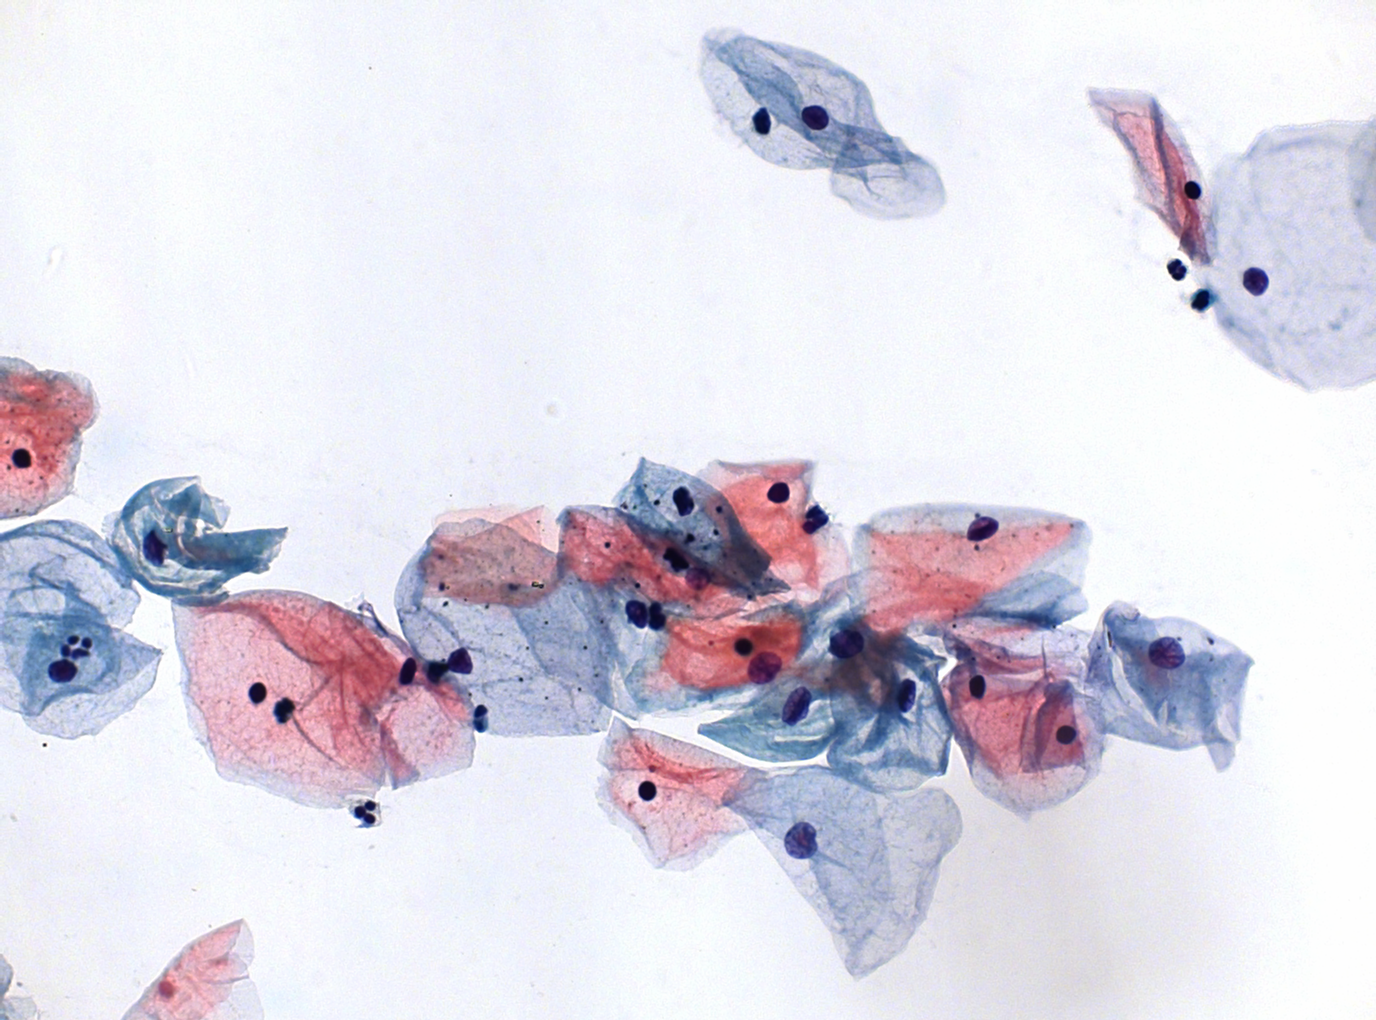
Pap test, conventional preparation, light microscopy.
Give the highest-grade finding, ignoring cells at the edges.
Negative for intraepithelial lesion or malignancy (NILM).
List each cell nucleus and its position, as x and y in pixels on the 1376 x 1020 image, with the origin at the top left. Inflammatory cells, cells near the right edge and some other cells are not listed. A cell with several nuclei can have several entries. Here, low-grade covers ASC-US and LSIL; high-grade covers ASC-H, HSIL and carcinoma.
1. NILM: x=818, y=114
2. NILM: x=763, y=119
3. NILM: x=1193, y=191
4. NILM: x=1260, y=277
5. NILM: x=24, y=456
6. NILM: x=780, y=490
7. NILM: x=686, y=498
8. NILM: x=986, y=526
9. NILM: x=157, y=550
10. NILM: x=699, y=578
11. NILM: x=645, y=611
12. NILM: x=848, y=642
13. NILM: x=742, y=643
14. NILM: x=1168, y=651
15. NILM: x=462, y=661
16. NILM: x=767, y=666
17. NILM: x=409, y=668
18. NILM: x=65, y=671
19. NILM: x=977, y=684
20. NILM: x=259, y=689
21. NILM: x=907, y=693
22. NILM: x=801, y=703
23. NILM: x=1069, y=732
24. NILM: x=648, y=792
25. NILM: x=802, y=840
Listed nuclei by grade: 25 NILM.